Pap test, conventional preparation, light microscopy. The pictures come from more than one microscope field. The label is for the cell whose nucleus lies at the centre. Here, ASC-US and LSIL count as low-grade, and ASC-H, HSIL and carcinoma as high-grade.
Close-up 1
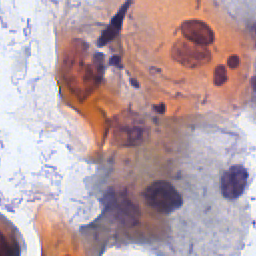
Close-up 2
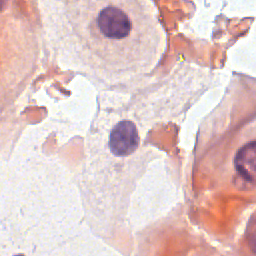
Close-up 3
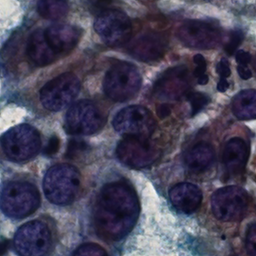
Close-up 1: negative for intraepithelial lesion or malignancy (NILM)
Close-up 2: negative for intraepithelial lesion or malignancy (NILM)
Close-up 3: high-grade squamous abnormality (ASC-H, HSIL or carcinoma)